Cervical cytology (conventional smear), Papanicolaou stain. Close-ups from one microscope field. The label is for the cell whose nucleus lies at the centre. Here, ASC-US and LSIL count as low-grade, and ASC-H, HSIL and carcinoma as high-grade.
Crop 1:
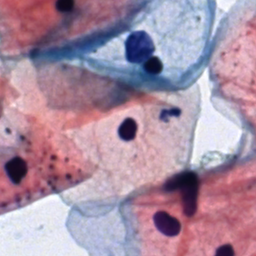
Classified as negative (NILM).
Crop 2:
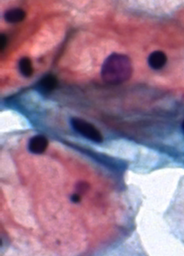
Classified as negative (NILM).
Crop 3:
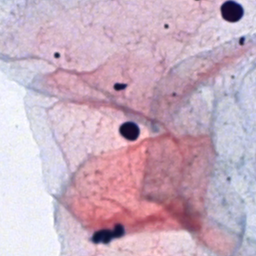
Interpretation: negative (NILM).
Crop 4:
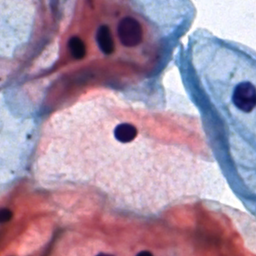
Read as negative (NILM).
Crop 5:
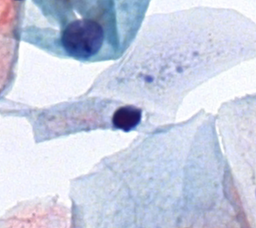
Read as negative (NILM).
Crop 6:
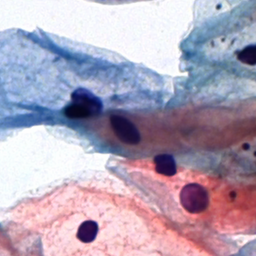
Classified as negative (NILM).
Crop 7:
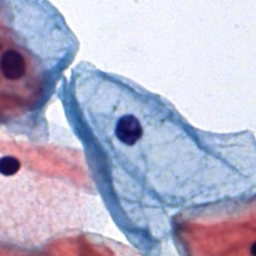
Classified as negative (NILM).
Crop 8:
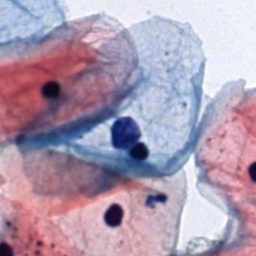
Interpretation: negative (NILM).